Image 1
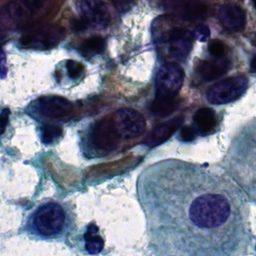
Pap test, conventional preparation, light microscopy.
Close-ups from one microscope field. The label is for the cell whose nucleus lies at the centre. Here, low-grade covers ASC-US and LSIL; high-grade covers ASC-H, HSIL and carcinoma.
Grade: high-grade range, ASC-H to squamous cell carcinoma
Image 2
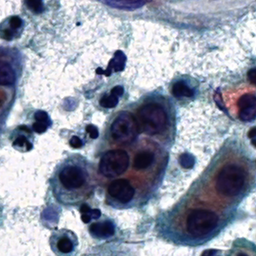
Grade: high-grade range, ASC-H to squamous cell carcinoma
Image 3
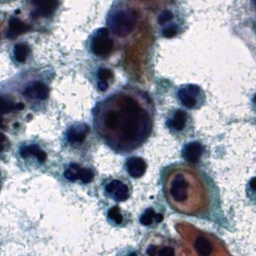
Grade: high-grade range, ASC-H to squamous cell carcinoma
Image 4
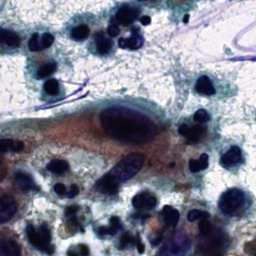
Grade: high-grade range, ASC-H to squamous cell carcinoma